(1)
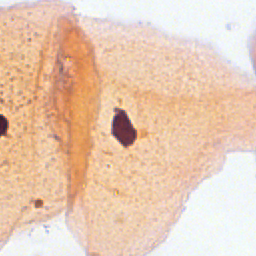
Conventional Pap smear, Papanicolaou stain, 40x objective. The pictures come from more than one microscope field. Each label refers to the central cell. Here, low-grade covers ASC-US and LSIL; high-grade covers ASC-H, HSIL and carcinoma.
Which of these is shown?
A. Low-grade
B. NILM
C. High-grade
B. NILM
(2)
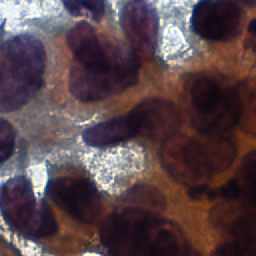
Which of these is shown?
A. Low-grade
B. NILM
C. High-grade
C. High-grade